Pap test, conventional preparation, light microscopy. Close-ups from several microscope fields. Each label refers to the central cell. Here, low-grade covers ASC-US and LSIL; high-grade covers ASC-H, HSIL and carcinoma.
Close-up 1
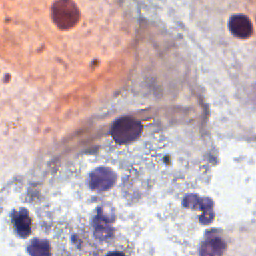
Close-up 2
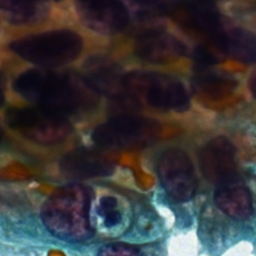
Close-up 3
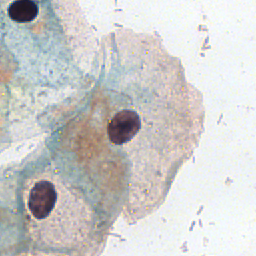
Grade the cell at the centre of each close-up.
Close-up 1: NILM
Close-up 2: high-grade
Close-up 3: NILM